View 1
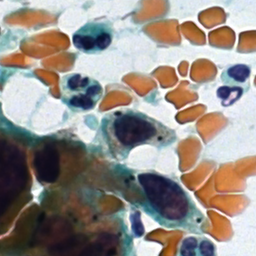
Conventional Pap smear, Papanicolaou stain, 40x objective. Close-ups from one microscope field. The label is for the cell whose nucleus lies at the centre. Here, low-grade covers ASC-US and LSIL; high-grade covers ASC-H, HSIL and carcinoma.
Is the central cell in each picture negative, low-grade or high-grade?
High-grade squamous abnormality (ASC-H, HSIL or carcinoma).
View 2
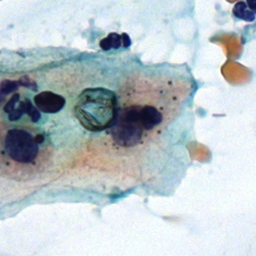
Seen here: NILM.
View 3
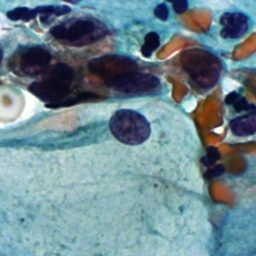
NILM.
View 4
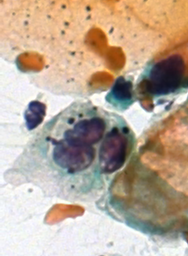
Seen here: high-grade squamous abnormality (ASC-H, HSIL or carcinoma).
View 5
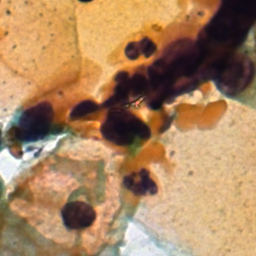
Interpretation: high-grade squamous abnormality (ASC-H, HSIL or carcinoma).